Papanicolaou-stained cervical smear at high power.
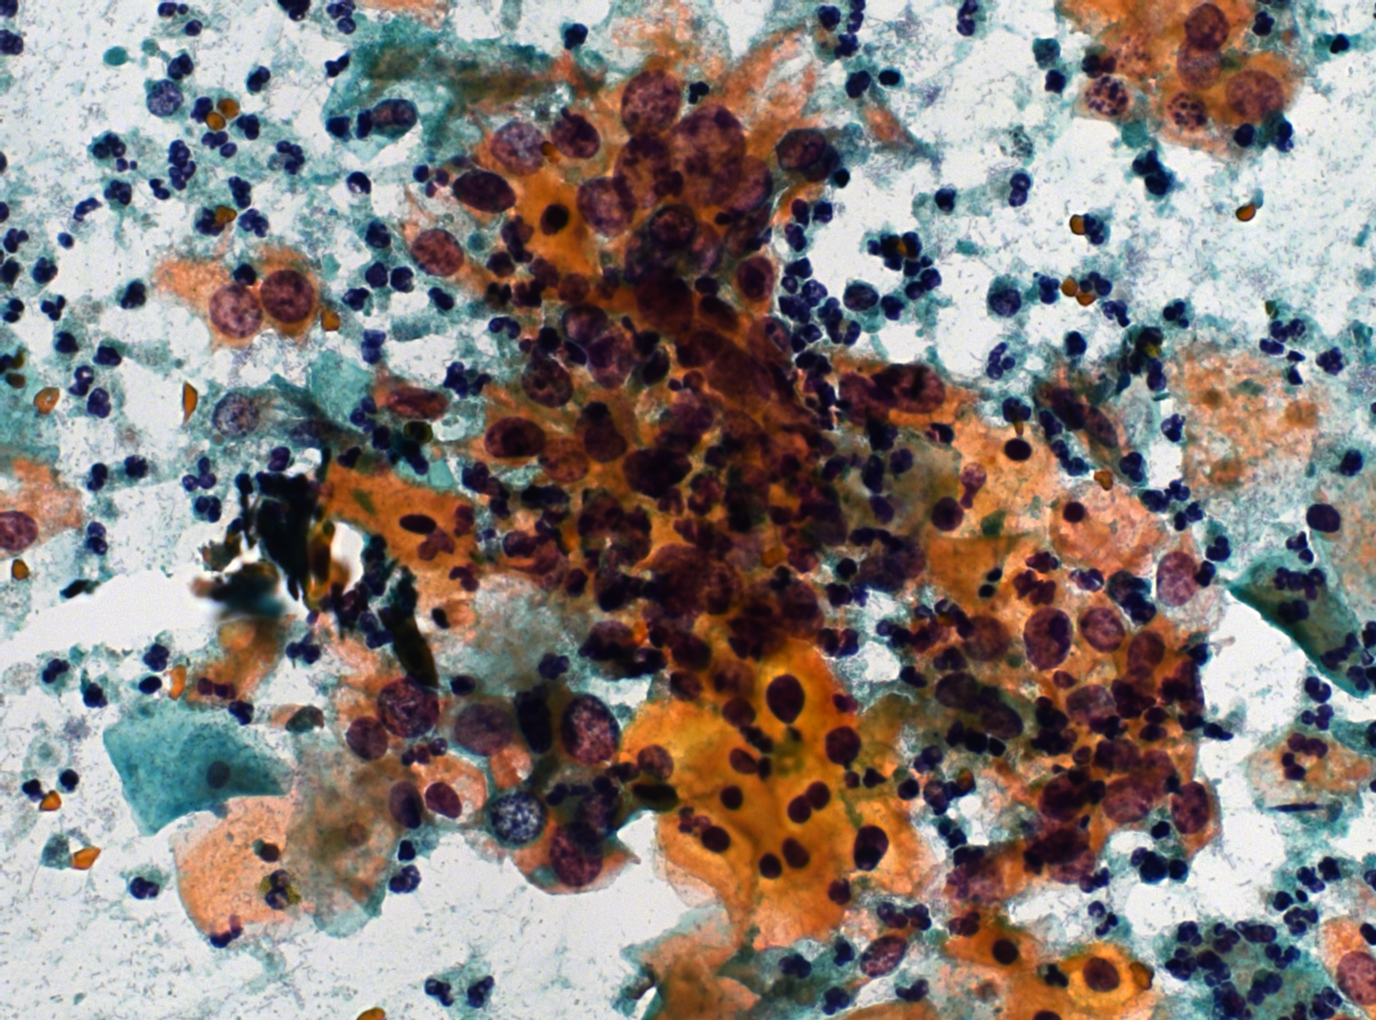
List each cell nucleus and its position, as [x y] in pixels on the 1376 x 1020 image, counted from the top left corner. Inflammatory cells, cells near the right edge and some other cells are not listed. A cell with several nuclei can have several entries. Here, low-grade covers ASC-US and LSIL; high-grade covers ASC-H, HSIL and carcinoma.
High-grade at [1210 26]
High-grade at [1200 56]
High-grade at [654 92]
High-grade at [1107 93]
High-grade at [1256 93]
High-grade at [165 99]
High-grade at [1190 105]
High-grade at [578 132]
High-grade at [518 149]
High-grade at [702 152]
High-grade at [804 152]
High-grade at [647 182]
High-grade at [746 186]
High-grade at [480 189]
High-grade at [612 198]
High-grade at [660 233]
High-grade at [692 245]
High-grade at [446 252]
High-grade at [756 281]
High-grade at [284 291]
High-grade at [663 296]
High-grade at [246 306]
High-grade at [716 308]
High-grade at [587 323]
High-grade at [705 345]
High-grade at [611 357]
High-grade at [545 381]
High-grade at [914 388]
High-grade at [855 394]
High-grade at [416 402]
High-grade at [1070 405]
High-grade at [239 420]
High-grade at [684 425]
High-grade at [1103 427]
High-grade at [512 432]
High-grade at [743 437]
High-grade at [600 441]
Low-grade at [1020 450]
High-grade at [564 455]
High-grade at [650 471]
High-grade at [785 476]
High-grade at [953 509]
Low-grade at [1075 512]
Low-grade at [417 524]
High-grade at [819 527]
Low-grade at [14 530]
High-grade at [908 561]
High-grade at [876 575]
High-grade at [1175 575]
High-grade at [719 584]
High-grade at [797 616]
High-grade at [1056 629]
High-grade at [1107 632]
High-grade at [603 639]
High-grade at [983 639]
High-grade at [1143 653]
High-grade at [968 683]
Low-grade at [786 693]
High-grade at [1088 705]
High-grade at [1004 708]
High-grade at [408 711]
Low-grade at [743 715]
High-grade at [483 726]
High-grade at [587 729]
High-grade at [366 734]
Low-grade at [843 742]
Low-grade at [654 762]
High-grade at [1122 764]
NILM at [212 774]
High-grade at [1148 776]
Low-grade at [822 790]
High-grade at [1062 792]
High-grade at [1136 798]
High-grade at [444 801]
Low-grade at [735 805]
High-grade at [407 806]
Low-grade at [805 808]
High-grade at [1191 812]
High-grade at [607 813]
High-grade at [516 815]
Low-grade at [876 835]
Low-grade at [717 841]
NILM at [275 848]
Low-grade at [798 850]
High-grade at [586 854]
Low-grade at [876 859]
High-grade at [1067 863]
Low-grade at [772 867]
High-grade at [981 875]
Low-grade at [1006 953]
High-grade at [885 954]
Low-grade at [1104 975]
Highest grade among these cells: high-grade (ASC-H or worse).